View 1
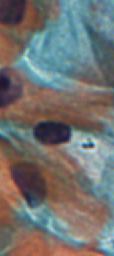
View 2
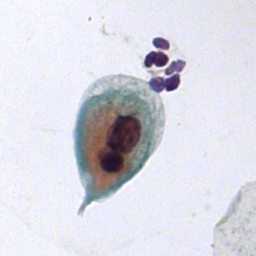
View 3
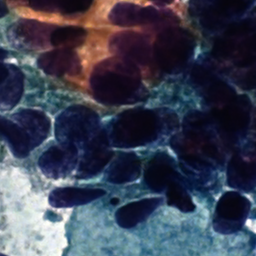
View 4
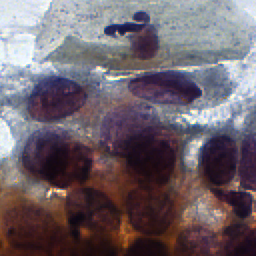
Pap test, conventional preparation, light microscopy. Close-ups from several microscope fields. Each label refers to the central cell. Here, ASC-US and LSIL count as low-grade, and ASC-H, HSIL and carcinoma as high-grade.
{"view_1": "NILM", "view_2": "NILM", "view_3": "high-grade", "view_4": "high-grade"}